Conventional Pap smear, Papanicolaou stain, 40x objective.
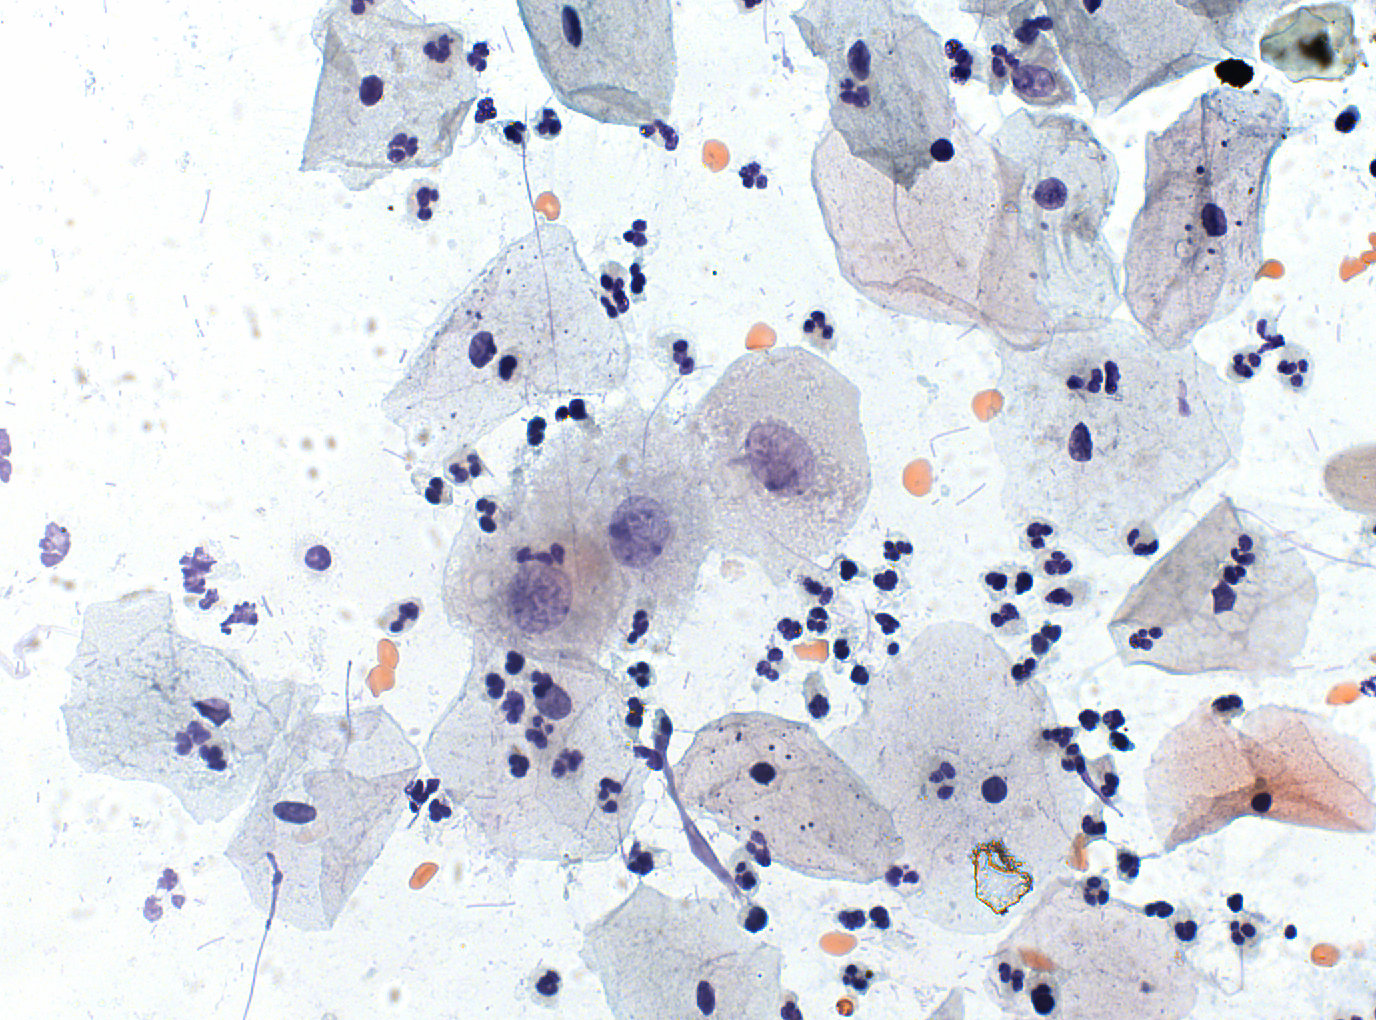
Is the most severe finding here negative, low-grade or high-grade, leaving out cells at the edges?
Low-grade range, ASC-US to LSIL.
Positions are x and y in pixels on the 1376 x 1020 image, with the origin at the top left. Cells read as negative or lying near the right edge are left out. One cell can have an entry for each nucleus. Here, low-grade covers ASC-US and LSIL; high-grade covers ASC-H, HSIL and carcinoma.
1. Low-grade range, ASC-US to LSIL: x=782, y=459
2. Low-grade range, ASC-US to LSIL: x=645, y=535
3. Low-grade range, ASC-US to LSIL: x=545, y=599